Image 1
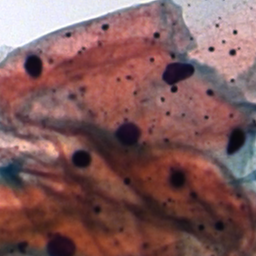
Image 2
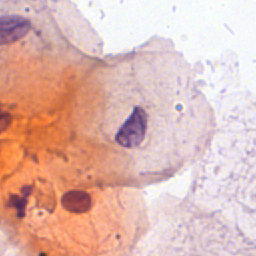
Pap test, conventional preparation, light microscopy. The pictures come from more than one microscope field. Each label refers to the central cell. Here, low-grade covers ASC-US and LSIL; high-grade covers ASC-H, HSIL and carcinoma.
Image 1: negative for intraepithelial lesion or malignancy (NILM)
Image 2: negative for intraepithelial lesion or malignancy (NILM)